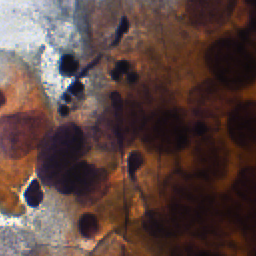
Papanicolaou-stained cervical smear at high power.
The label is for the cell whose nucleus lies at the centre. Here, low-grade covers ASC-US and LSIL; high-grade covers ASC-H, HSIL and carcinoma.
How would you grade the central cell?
Interpretation: high-grade squamous abnormality (ASC-H, HSIL or carcinoma).